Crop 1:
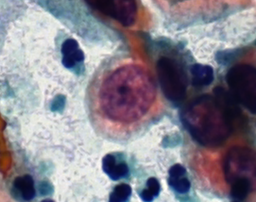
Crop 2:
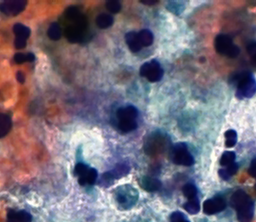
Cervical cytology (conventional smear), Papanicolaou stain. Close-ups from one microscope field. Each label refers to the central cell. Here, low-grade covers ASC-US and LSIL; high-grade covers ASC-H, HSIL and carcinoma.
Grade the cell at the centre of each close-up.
Crop 1: high-grade
Crop 2: negative for intraepithelial lesion or malignancy (NILM)